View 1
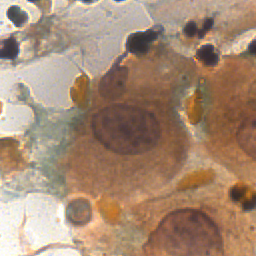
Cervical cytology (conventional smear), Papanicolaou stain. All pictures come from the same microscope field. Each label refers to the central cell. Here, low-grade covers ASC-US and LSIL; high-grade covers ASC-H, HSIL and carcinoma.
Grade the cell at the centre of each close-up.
Low-grade (ASC-US or LSIL).
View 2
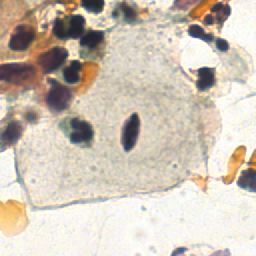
Seen here: negative for intraepithelial lesion or malignancy (NILM).
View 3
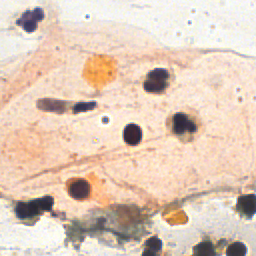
Negative for intraepithelial lesion or malignancy (NILM).